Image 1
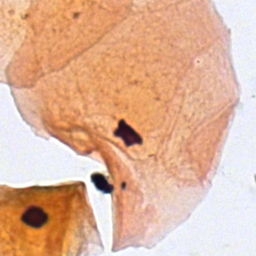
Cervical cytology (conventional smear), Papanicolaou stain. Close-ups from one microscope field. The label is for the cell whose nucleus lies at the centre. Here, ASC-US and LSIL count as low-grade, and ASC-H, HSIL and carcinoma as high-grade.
{"grade": "NILM"}
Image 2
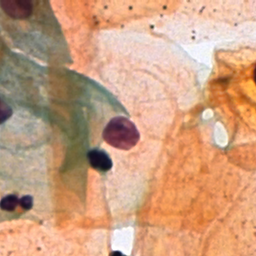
{"grade": "NILM"}
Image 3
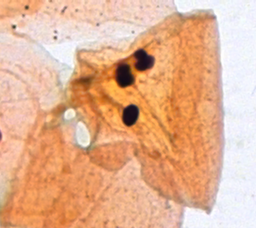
{"grade": "NILM"}